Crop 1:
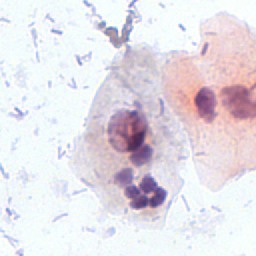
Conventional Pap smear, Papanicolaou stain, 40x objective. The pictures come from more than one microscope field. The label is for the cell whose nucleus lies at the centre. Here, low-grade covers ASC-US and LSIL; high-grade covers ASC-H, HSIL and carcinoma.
Seen here: NILM.
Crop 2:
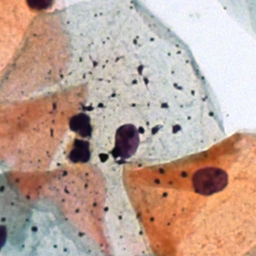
Read as NILM.
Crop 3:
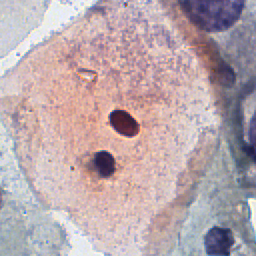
NILM.
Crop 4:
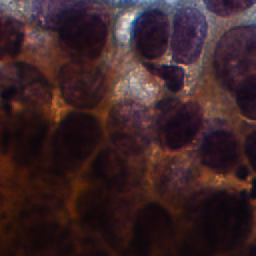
Read as high-grade (ASC-H or worse).
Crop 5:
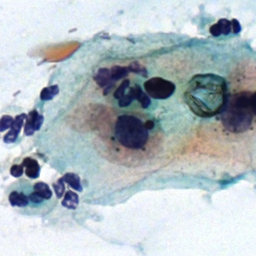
Classified as NILM.